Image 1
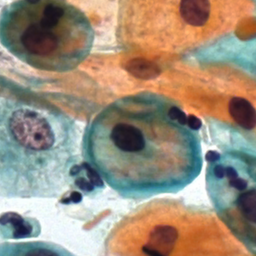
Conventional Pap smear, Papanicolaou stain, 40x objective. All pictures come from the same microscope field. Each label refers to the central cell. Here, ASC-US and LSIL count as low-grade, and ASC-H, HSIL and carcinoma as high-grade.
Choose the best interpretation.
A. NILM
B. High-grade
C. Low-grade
A. NILM
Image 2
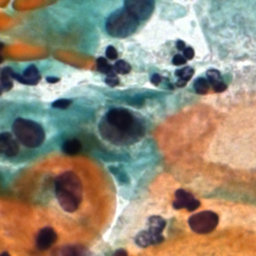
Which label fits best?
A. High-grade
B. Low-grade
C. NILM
C. NILM
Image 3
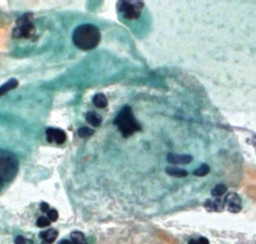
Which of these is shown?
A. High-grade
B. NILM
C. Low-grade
B. NILM